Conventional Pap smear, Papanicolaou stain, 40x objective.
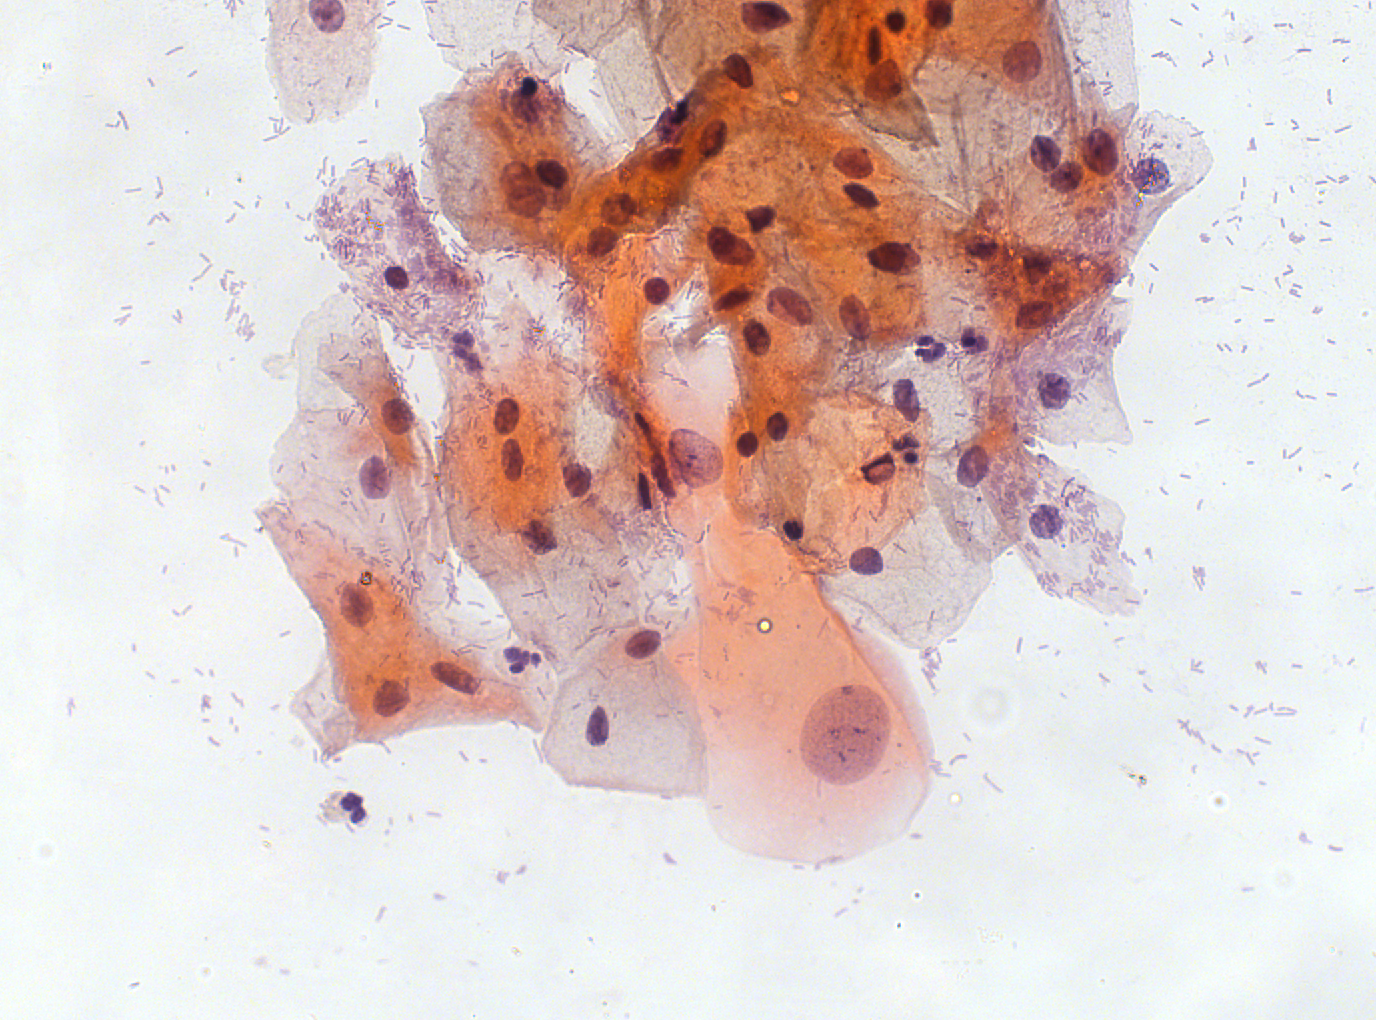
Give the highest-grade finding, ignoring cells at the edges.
Low-grade (ASC-US or LSIL).
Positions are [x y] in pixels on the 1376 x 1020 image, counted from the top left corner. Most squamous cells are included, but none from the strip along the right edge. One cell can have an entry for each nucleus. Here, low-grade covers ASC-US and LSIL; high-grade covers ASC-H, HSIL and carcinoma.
1. NILM: [328 11]
2. NILM: [763 12]
3. NILM: [1020 61]
4. NILM: [734 70]
5. NILM: [896 77]
6. NILM: [668 124]
7. NILM: [704 137]
8. NILM: [1041 146]
9. NILM: [1092 149]
10. NILM: [666 157]
11. NILM: [855 157]
12. NILM: [549 166]
13. NILM: [1061 172]
14. NILM: [1146 175]
15. NILM: [515 178]
16. NILM: [866 196]
17. NILM: [527 199]
18. NILM: [620 208]
19. NILM: [764 215]
20. NILM: [614 235]
21. NILM: [987 245]
22. NILM: [728 247]
23. NILM: [891 259]
24. NILM: [1031 260]
25. NILM: [396 283]
26. NILM: [662 290]
27. NILM: [738 296]
28. NILM: [792 302]
29. NILM: [863 310]
30. NILM: [1032 311]
31. NILM: [756 329]
32. NILM: [906 403]
33. NILM: [399 412]
34. NILM: [780 419]
35. NILM: [510 421]
36. NILM: [753 440]
37. NILM: [512 454]
38. Low-grade: [698 460]
39. NILM: [963 461]
40. NILM: [872 464]
41. NILM: [569 470]
42. NILM: [372 479]
43. NILM: [1046 517]
44. NILM: [794 527]
45. NILM: [540 530]
46. NILM: [857 556]
47. NILM: [357 611]
48. NILM: [633 641]
49. NILM: [459 672]
50. NILM: [405 684]
51. NILM: [605 726]
52. Low-grade: [843 733]